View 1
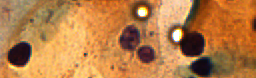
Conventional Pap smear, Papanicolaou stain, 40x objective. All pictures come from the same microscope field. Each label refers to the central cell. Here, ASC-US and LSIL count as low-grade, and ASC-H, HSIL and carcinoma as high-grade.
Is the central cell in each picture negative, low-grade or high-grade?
Negative (NILM).
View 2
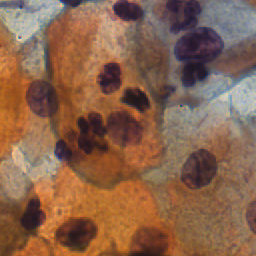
Interpretation: negative (NILM).
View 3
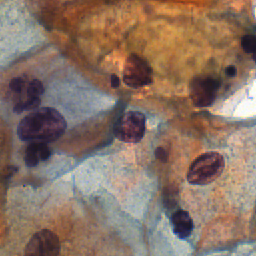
Read as negative (NILM).